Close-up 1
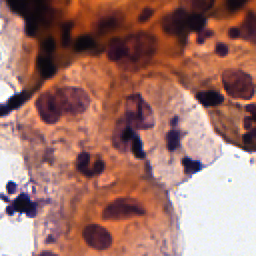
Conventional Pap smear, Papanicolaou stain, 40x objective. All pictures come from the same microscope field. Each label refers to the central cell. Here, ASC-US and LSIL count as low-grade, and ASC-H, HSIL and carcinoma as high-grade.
Interpretation: negative (NILM).
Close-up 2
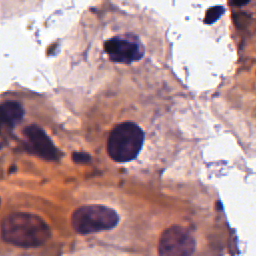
Read as atypical or low-grade squamous change (ASC-US or LSIL).
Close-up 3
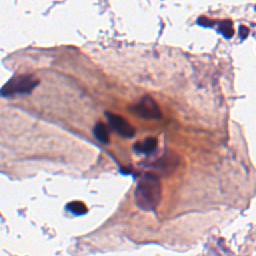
Read as negative (NILM).
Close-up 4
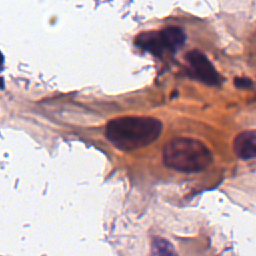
Atypical or low-grade squamous change (ASC-US or LSIL).
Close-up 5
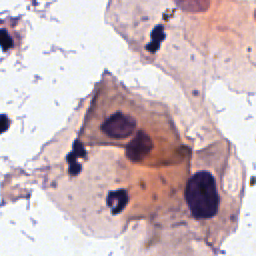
Interpretation: negative (NILM).
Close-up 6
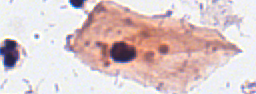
Read as negative (NILM).
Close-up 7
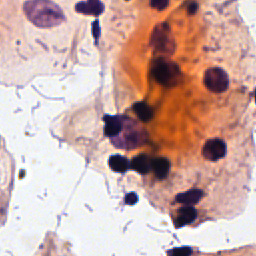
Read as negative (NILM).
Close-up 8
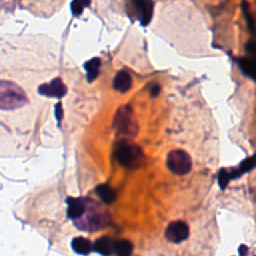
Classified as negative (NILM).